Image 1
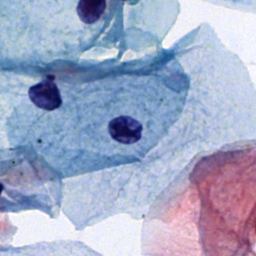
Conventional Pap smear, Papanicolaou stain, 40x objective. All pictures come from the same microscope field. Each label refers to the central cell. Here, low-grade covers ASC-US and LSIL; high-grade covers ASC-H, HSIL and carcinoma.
Classified as NILM.
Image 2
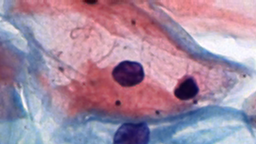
Seen here: NILM.
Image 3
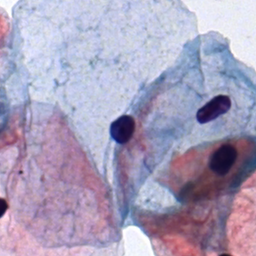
Read as NILM.
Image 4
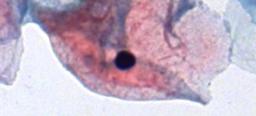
Interpretation: NILM.
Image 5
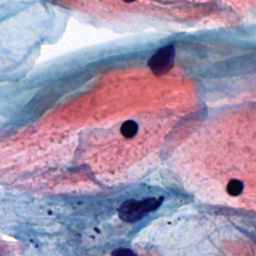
Read as NILM.
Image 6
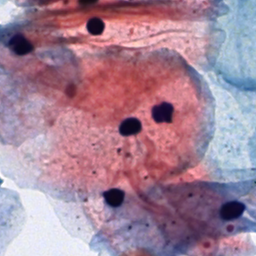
NILM.
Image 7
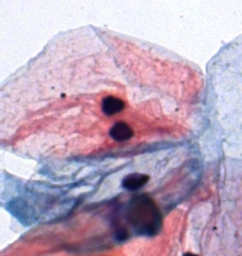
NILM.
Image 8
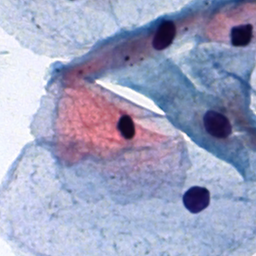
NILM.